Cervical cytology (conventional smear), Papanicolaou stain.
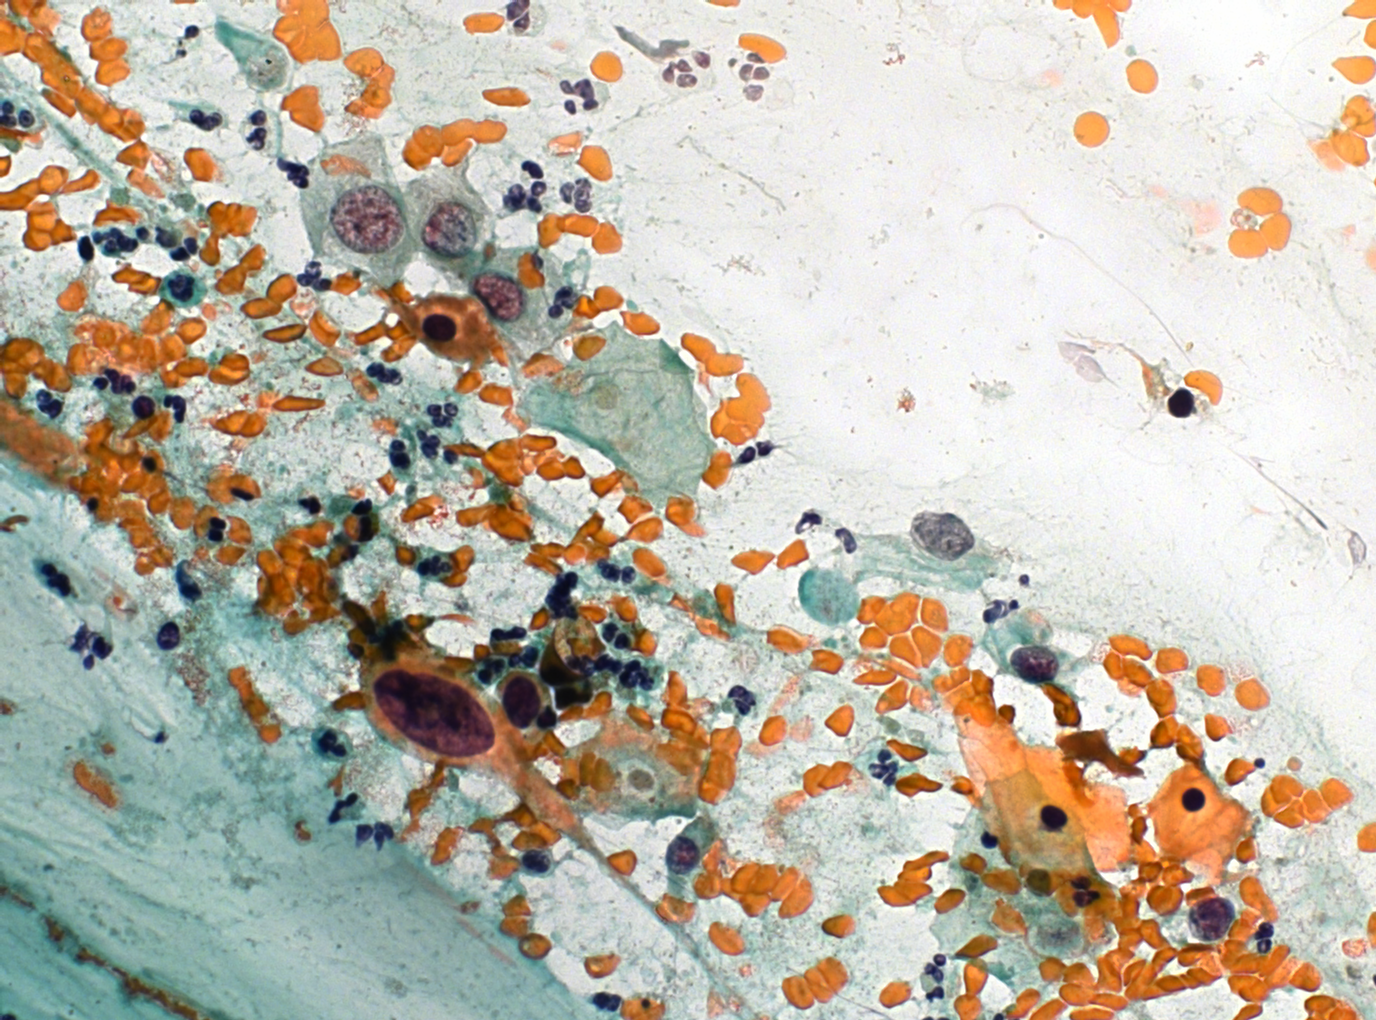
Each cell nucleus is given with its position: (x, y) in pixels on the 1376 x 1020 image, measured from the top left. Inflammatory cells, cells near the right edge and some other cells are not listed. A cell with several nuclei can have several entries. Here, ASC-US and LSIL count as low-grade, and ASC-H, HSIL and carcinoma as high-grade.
- (371, 219): high-grade
- (461, 224): high-grade
- (504, 290): high-grade
- (443, 328): NILM
- (942, 534): high-grade
- (1026, 660): high-grade
- (554, 665): high-grade
- (521, 704): high-grade
- (437, 716): high-grade
- (1185, 804): NILM
- (1053, 821): NILM
- (684, 848): NILM
- (1208, 923): high-grade
Most severe finding listed: high-grade squamous abnormality (ASC-H, HSIL or carcinoma).